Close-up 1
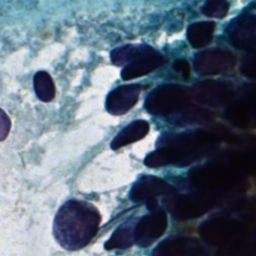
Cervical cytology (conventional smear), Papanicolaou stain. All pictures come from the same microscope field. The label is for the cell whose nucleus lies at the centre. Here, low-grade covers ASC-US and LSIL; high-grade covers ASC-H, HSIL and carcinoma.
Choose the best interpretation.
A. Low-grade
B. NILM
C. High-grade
C. High-grade
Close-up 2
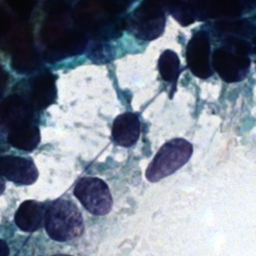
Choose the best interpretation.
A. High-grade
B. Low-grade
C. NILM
A. High-grade
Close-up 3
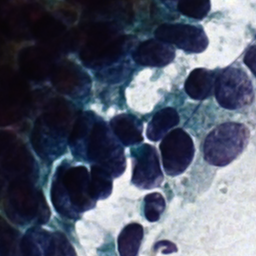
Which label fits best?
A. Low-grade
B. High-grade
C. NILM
B. High-grade